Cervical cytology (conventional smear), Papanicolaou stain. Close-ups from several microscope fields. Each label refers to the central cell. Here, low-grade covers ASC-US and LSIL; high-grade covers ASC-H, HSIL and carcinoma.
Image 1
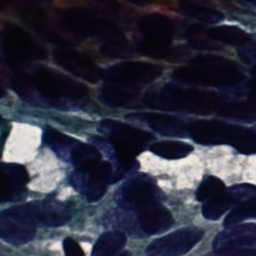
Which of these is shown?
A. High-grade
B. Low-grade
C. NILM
A. High-grade
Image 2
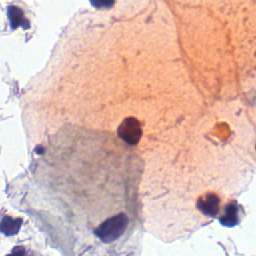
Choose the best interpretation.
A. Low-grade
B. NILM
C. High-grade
B. NILM